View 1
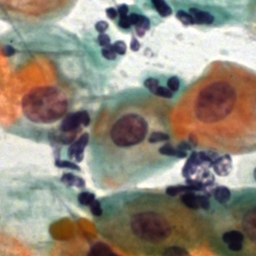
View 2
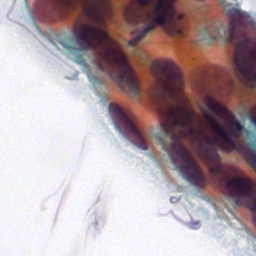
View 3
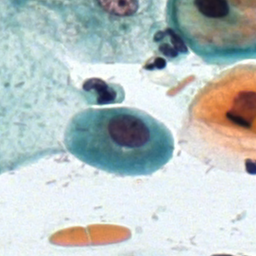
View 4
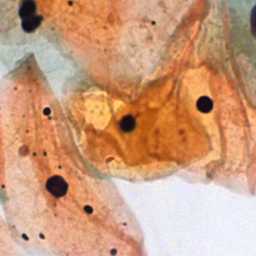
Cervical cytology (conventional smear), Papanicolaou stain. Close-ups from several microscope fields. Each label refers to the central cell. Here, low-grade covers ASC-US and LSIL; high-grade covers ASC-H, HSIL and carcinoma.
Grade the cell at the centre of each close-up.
View 1: negative (NILM)
View 2: high-grade range, ASC-H to squamous cell carcinoma
View 3: negative (NILM)
View 4: negative (NILM)